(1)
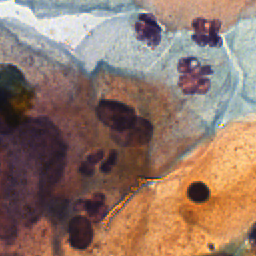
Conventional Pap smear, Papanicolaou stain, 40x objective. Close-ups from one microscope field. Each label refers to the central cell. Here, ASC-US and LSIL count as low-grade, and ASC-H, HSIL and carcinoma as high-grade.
Seen here: negative (NILM).
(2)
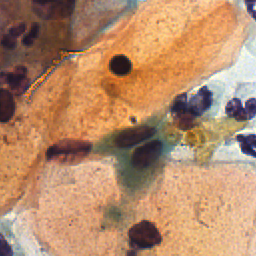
Classified as negative (NILM).
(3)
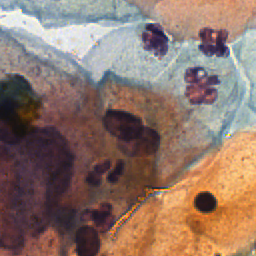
Read as negative (NILM).
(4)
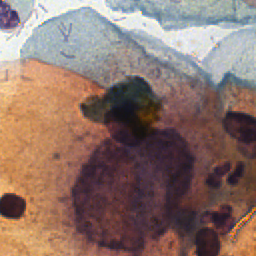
Read as negative (NILM).